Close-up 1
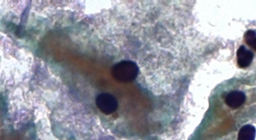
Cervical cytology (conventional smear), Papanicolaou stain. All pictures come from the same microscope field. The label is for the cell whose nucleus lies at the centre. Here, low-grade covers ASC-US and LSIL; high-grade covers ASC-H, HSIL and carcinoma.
Interpretation: NILM.
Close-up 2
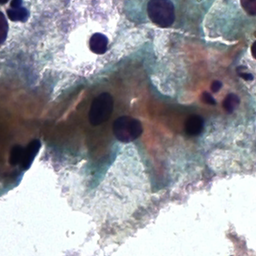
Seen here: NILM.
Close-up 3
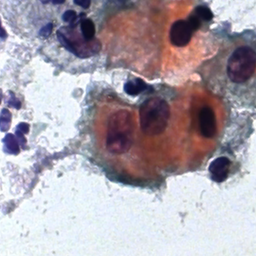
Interpretation: NILM.
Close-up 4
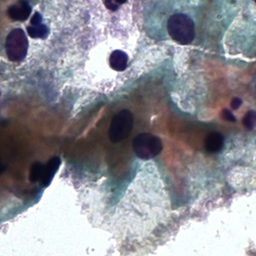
NILM.
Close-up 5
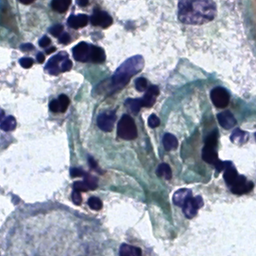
Classified as NILM.